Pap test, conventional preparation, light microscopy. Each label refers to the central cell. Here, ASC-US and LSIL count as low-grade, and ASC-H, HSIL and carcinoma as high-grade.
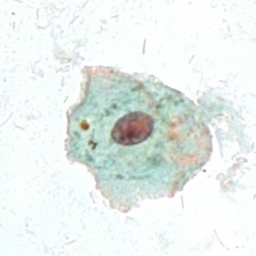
{"grade": "NILM"}